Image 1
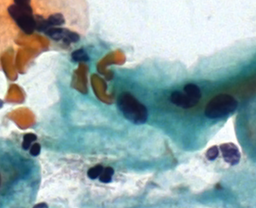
Pap test, conventional preparation, light microscopy.
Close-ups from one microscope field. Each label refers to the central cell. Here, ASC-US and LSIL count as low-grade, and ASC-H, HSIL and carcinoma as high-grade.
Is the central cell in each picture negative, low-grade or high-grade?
Read as NILM.
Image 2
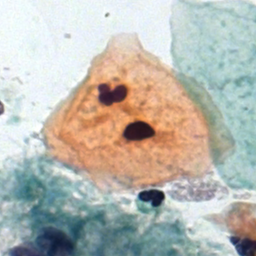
NILM.
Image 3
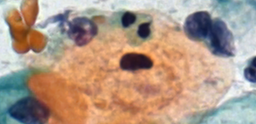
NILM.
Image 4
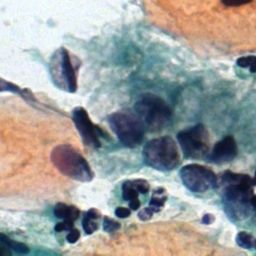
Classified as NILM.